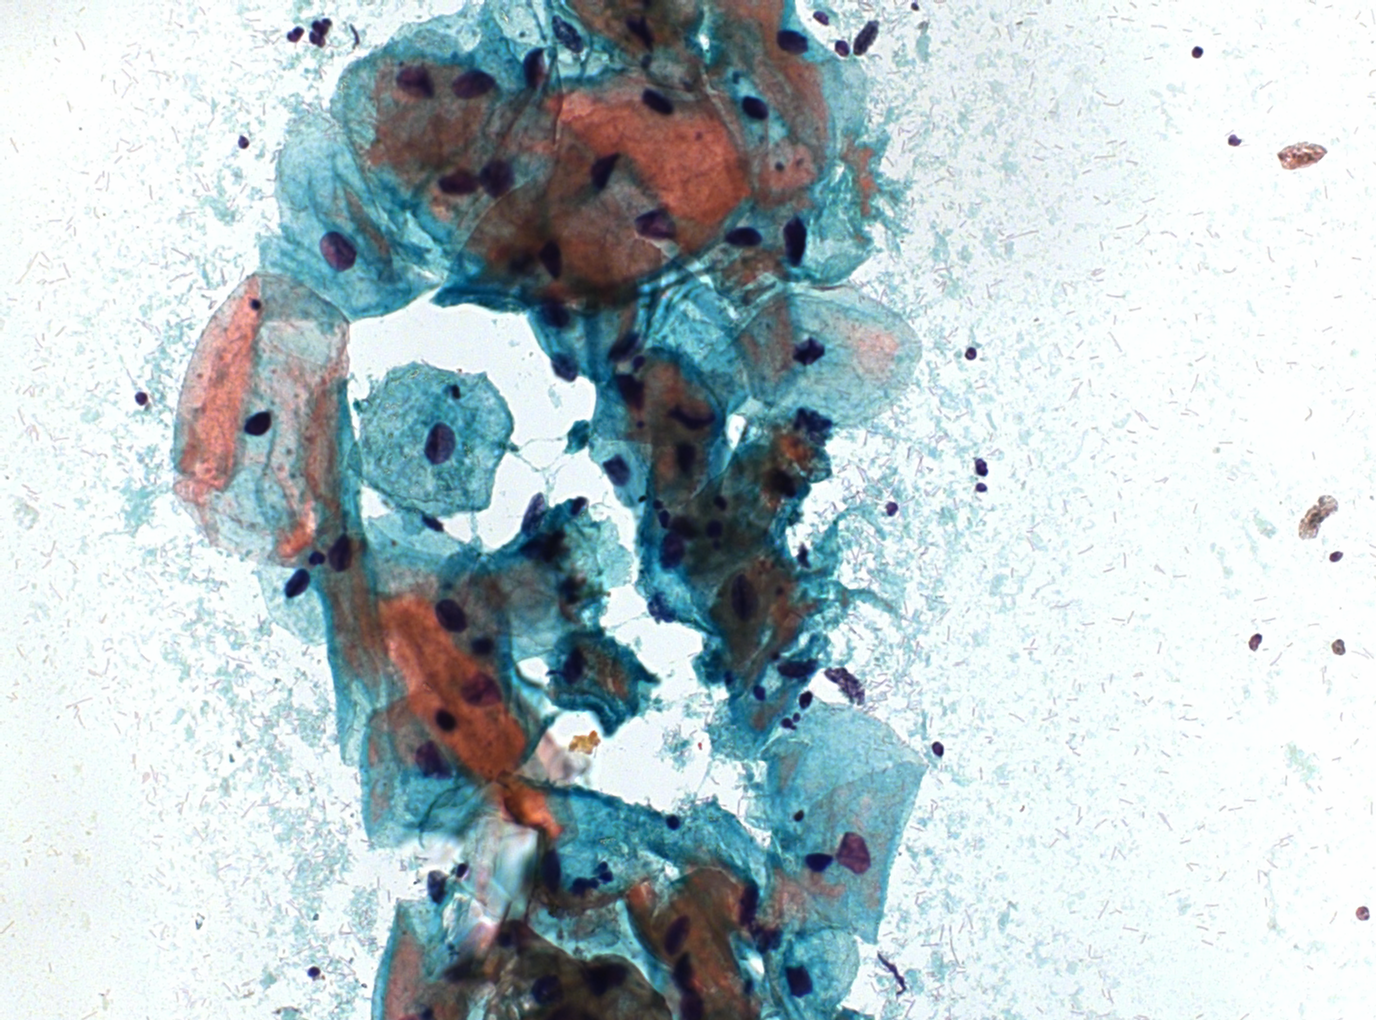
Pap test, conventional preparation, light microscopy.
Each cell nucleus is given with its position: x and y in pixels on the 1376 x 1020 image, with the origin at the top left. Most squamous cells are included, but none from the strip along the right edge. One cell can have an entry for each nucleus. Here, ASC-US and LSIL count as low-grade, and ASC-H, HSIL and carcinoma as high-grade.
NILM at x=540, y=65
NILM at x=413, y=77
NILM at x=482, y=82
NILM at x=658, y=99
NILM at x=757, y=108
NILM at x=502, y=174
NILM at x=608, y=174
NILM at x=463, y=182
NILM at x=658, y=222
NILM at x=739, y=234
NILM at x=789, y=242
NILM at x=549, y=254
NILM at x=344, y=255
NILM at x=628, y=344
NILM at x=807, y=348
NILM at x=634, y=394
NILM at x=260, y=423
NILM at x=442, y=442
NILM at x=685, y=458
NILM at x=618, y=468
NILM at x=782, y=484
NILM at x=540, y=543
NILM at x=677, y=548
NILM at x=344, y=549
NILM at x=283, y=587
NILM at x=750, y=600
NILM at x=454, y=619
NILM at x=578, y=660
NILM at x=484, y=693
NILM at x=449, y=720
NILM at x=428, y=757
NILM at x=858, y=854
NILM at x=814, y=859
NILM at x=557, y=867
NILM at x=750, y=908
NILM at x=682, y=932
NILM at x=608, y=977
NILM at x=798, y=980
NILM at x=550, y=987
Listed nuclei by grade: 39 NILM.
Most severe finding listed: NILM.